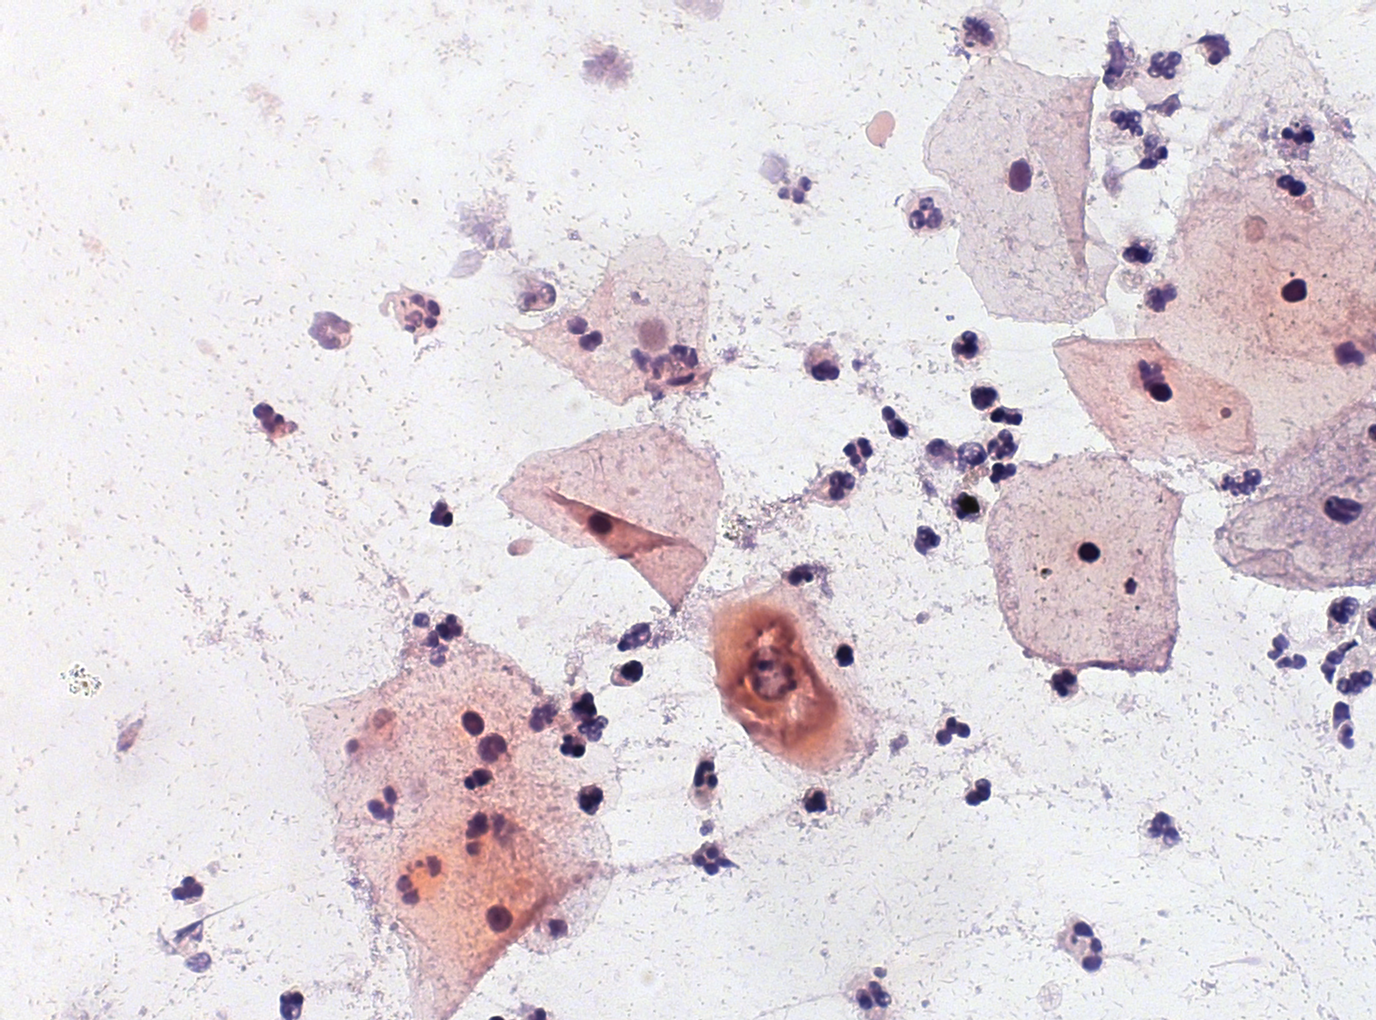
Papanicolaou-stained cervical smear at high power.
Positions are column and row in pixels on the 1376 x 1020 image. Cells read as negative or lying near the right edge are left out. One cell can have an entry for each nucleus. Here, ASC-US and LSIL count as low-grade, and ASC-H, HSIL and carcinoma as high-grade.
- column 772, row 673: atypical or low-grade squamous change (ASC-US or LSIL)
Most severe finding listed: low-grade (ASC-US or LSIL).